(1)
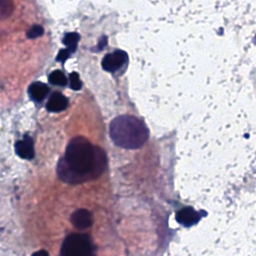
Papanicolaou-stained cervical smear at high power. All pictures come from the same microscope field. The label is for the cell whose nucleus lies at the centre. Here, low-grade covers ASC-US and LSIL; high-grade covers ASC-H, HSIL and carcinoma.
{"grade": "NILM"}
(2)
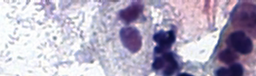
{"grade": "NILM"}